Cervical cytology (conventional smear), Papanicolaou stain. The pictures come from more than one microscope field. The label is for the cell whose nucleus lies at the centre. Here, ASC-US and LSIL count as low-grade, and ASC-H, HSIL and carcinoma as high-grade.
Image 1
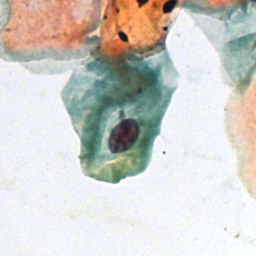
Interpretation: negative (NILM).
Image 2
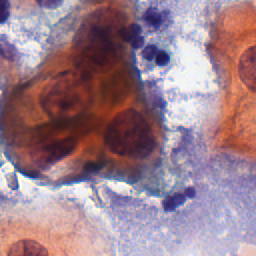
Low-grade range, ASC-US to LSIL.